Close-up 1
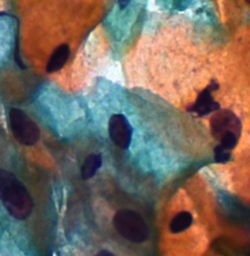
Conventional Pap smear, Papanicolaou stain, 40x objective.
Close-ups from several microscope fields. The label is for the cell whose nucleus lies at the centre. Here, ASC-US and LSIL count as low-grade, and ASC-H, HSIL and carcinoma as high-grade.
Grade: negative (NILM)
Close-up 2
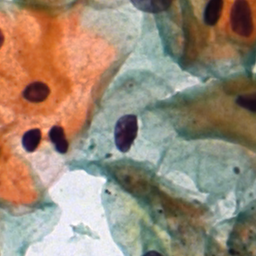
Grade: negative (NILM)
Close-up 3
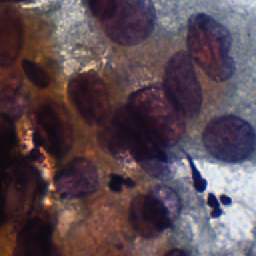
Grade: high-grade (ASC-H or worse)
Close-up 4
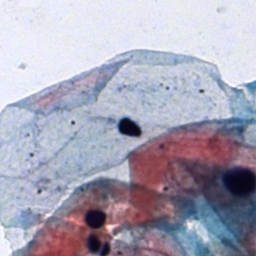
Grade: negative (NILM)
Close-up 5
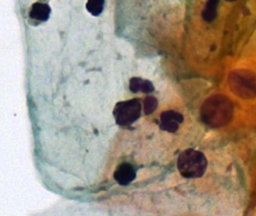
Grade: negative (NILM)
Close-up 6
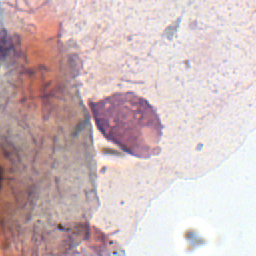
Grade: low-grade
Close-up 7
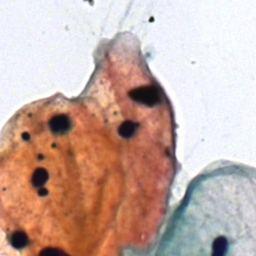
Grade: negative (NILM)
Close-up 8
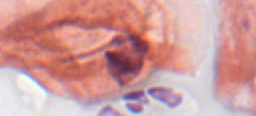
Grade: low-grade